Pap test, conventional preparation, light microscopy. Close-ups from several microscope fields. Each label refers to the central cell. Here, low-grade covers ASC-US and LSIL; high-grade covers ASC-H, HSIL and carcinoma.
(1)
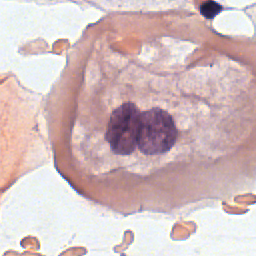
Interpretation: low-grade (ASC-US or LSIL).
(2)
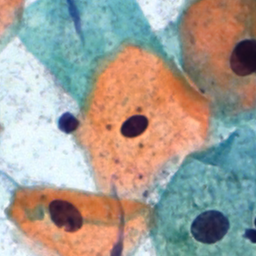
Seen here: negative for intraepithelial lesion or malignancy (NILM).
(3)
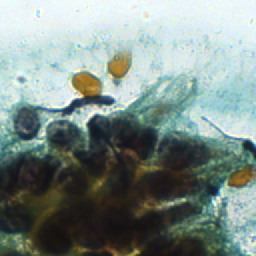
Classified as high-grade squamous abnormality (ASC-H, HSIL or carcinoma).